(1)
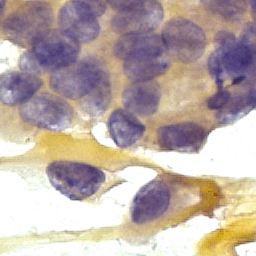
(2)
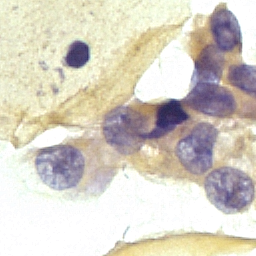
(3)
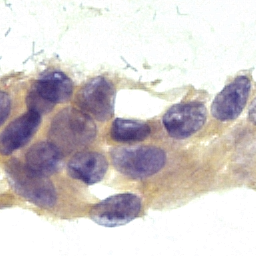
Conventional Pap smear, Papanicolaou stain, 40x objective.
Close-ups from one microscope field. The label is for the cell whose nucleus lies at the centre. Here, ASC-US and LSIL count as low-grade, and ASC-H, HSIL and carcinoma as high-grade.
Image 1: negative (NILM)
Image 2: negative (NILM)
Image 3: negative (NILM)